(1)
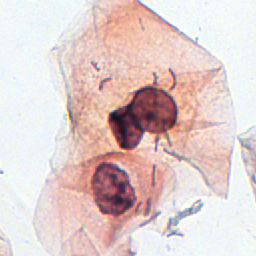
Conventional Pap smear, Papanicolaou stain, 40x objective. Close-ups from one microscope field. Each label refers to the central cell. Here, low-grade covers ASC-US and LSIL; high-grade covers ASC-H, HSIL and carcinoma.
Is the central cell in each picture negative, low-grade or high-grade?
Low-grade.
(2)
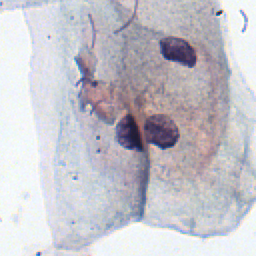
Interpretation: NILM.